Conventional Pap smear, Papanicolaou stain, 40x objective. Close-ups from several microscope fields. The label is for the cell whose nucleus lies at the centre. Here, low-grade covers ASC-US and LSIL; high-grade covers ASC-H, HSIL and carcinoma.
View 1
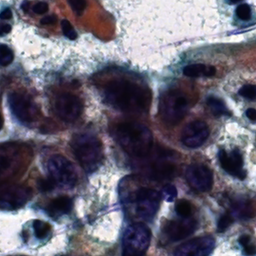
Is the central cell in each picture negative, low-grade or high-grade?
Read as high-grade squamous abnormality (ASC-H, HSIL or carcinoma).
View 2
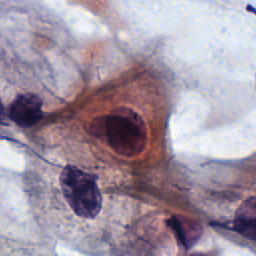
Read as negative (NILM).
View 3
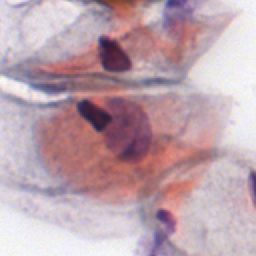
Classified as low-grade range, ASC-US to LSIL.
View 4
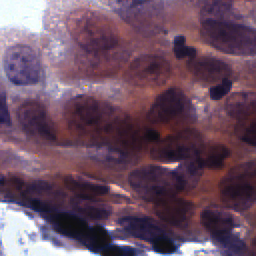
Classified as high-grade squamous abnormality (ASC-H, HSIL or carcinoma).